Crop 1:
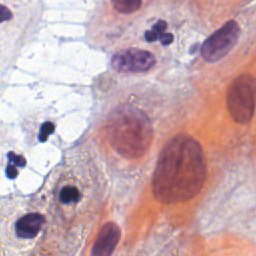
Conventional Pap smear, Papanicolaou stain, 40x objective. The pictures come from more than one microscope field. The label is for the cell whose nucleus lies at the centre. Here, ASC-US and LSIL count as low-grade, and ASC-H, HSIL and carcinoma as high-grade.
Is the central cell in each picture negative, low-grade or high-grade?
Seen here: low-grade range, ASC-US to LSIL.
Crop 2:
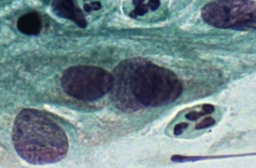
Low-grade range, ASC-US to LSIL.
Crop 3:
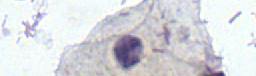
Negative (NILM).
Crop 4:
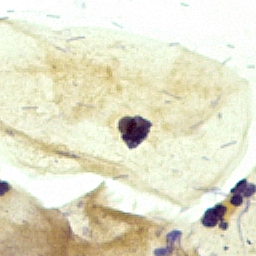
Classified as negative (NILM).
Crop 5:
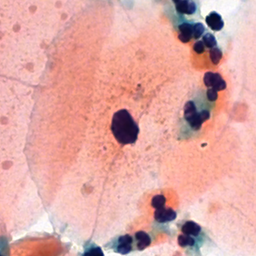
Seen here: negative (NILM).
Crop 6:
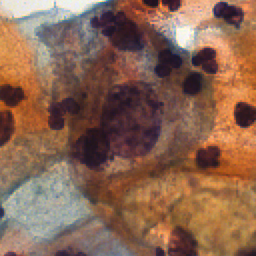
Low-grade range, ASC-US to LSIL.